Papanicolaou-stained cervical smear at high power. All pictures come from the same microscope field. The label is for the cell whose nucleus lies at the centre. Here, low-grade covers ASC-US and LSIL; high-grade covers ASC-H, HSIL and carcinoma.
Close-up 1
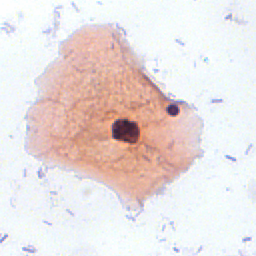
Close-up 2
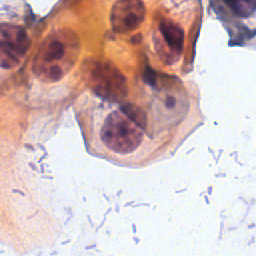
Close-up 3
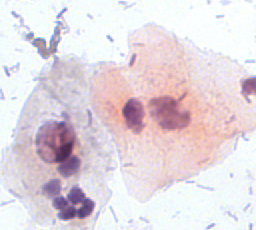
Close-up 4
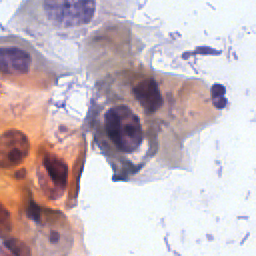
Close-up 1: NILM
Close-up 2: low-grade
Close-up 3: NILM
Close-up 4: low-grade